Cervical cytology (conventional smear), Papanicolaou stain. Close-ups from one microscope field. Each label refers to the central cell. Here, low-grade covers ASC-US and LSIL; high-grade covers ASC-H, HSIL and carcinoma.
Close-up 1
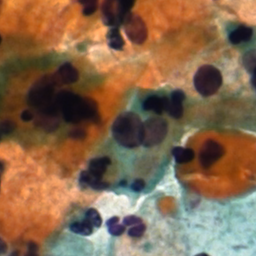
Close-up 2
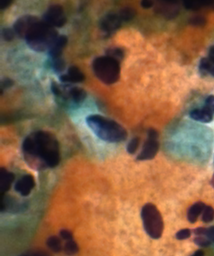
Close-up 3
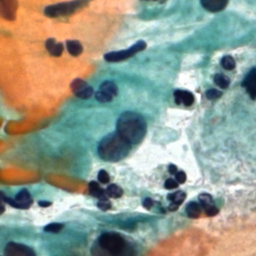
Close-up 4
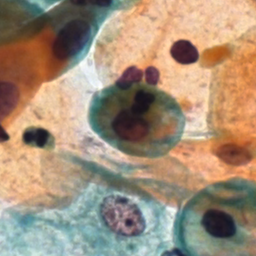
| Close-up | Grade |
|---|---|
| 1 | NILM |
| 2 | NILM |
| 3 | NILM |
| 4 | NILM |